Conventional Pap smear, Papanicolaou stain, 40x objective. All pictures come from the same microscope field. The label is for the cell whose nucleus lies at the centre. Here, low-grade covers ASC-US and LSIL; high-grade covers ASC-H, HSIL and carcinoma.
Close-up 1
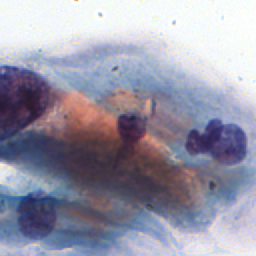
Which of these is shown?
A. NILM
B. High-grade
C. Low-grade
A. NILM
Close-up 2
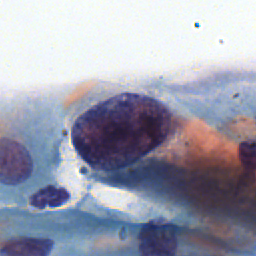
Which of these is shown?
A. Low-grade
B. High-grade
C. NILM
A. Low-grade